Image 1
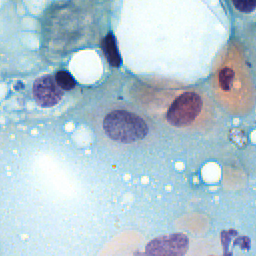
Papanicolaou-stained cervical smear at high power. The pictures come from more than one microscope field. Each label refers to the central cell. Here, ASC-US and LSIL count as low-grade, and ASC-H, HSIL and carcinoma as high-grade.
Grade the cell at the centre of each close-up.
Negative (NILM).
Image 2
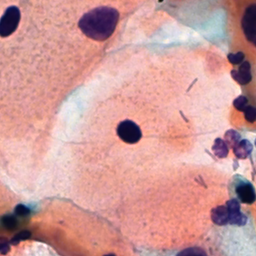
Classified as negative (NILM).
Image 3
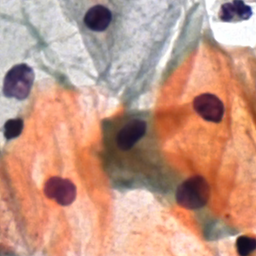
Negative (NILM).
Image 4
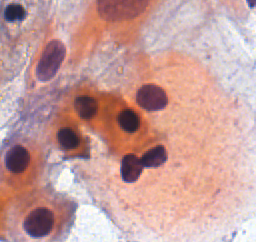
Classified as negative (NILM).